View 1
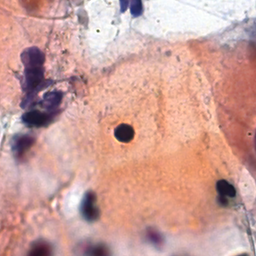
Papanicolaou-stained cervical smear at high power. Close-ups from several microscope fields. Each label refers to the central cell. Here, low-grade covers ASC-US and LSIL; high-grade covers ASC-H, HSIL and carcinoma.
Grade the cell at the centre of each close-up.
Negative for intraepithelial lesion or malignancy (NILM).
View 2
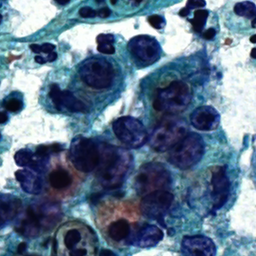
Seen here: high-grade (ASC-H or worse).
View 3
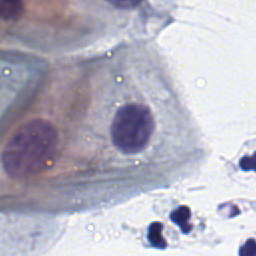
Interpretation: low-grade range, ASC-US to LSIL.
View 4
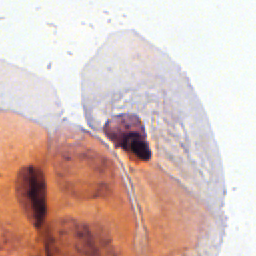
Low-grade range, ASC-US to LSIL.
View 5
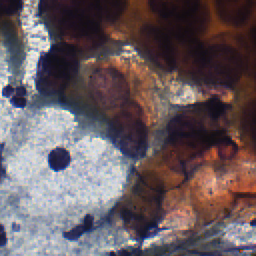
High-grade (ASC-H or worse).
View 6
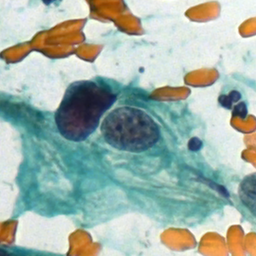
Read as low-grade range, ASC-US to LSIL.